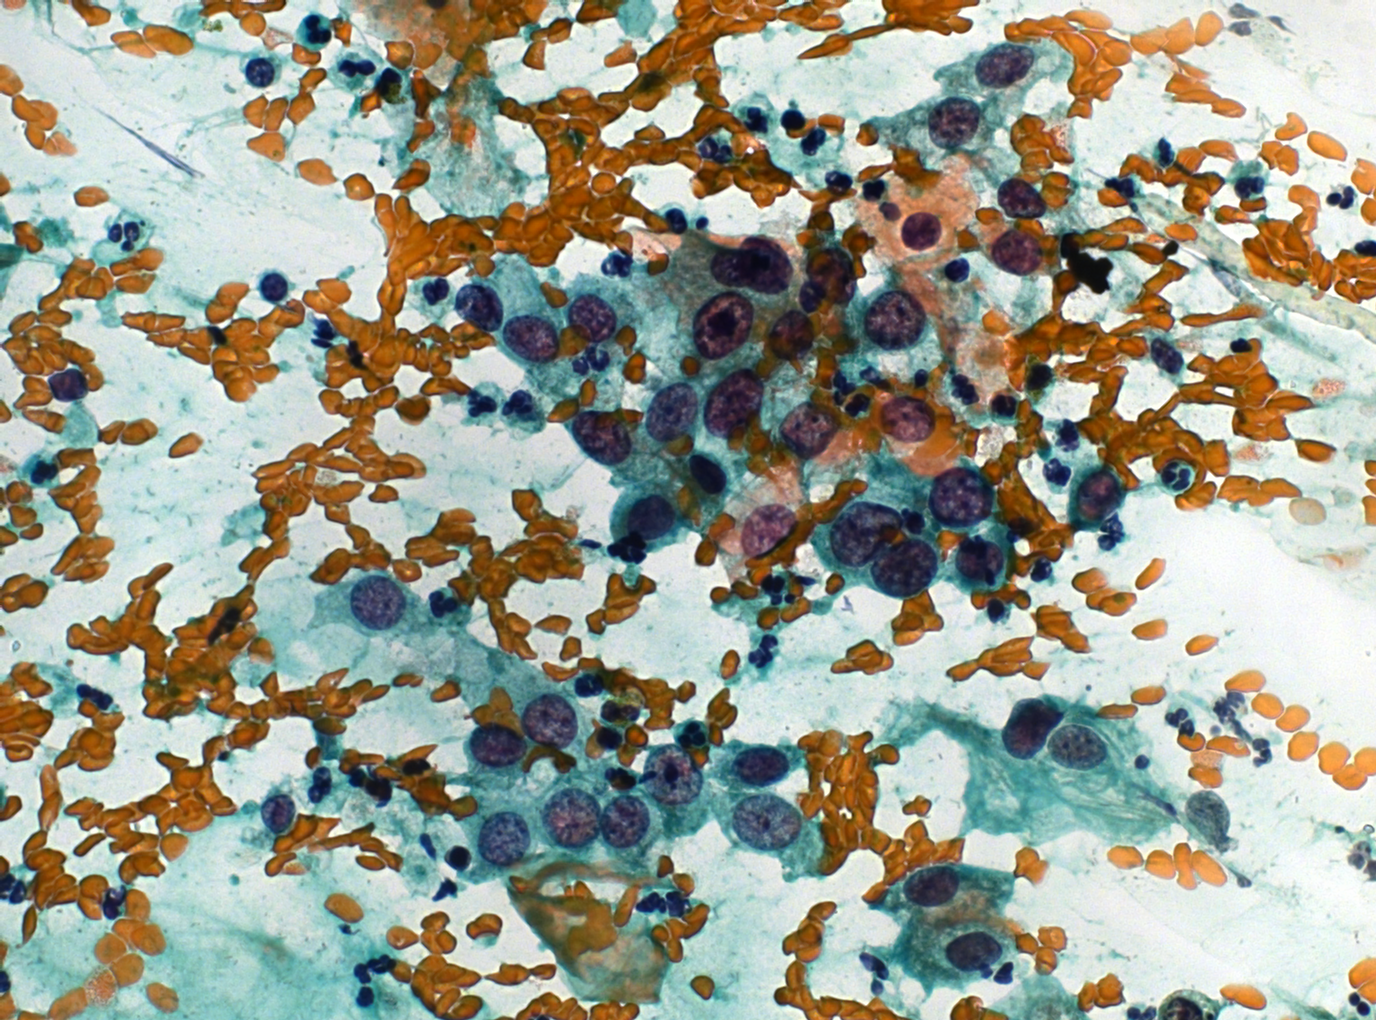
Cervical cytology (conventional smear), Papanicolaou stain.
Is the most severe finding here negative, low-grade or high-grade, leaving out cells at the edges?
High-grade (ASC-H or worse).
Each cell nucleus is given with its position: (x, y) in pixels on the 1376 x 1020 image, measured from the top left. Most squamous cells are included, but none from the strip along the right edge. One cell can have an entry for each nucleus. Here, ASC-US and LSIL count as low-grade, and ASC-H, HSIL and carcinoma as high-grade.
High-grade range, ASC-H to squamous cell carcinoma: (1005, 62); (942, 120); (1022, 200); (1020, 257); (761, 263); (731, 264); (833, 270); (486, 303); (720, 312); (897, 312); (594, 315); (534, 332); (794, 332); (729, 396); (674, 404); (915, 419); (812, 431); (597, 434); (707, 477); (1094, 491); (957, 494); (648, 512); (768, 528); (863, 533); (987, 554); (900, 566); (384, 605); (548, 722); (492, 747); (770, 755); (684, 774); (567, 813); (621, 816); (767, 818); (513, 830); (935, 885); (965, 954)
Low-grade (ASC-US or LSIL): (1028, 725); (1075, 746)
Negative (NILM): (928, 232)